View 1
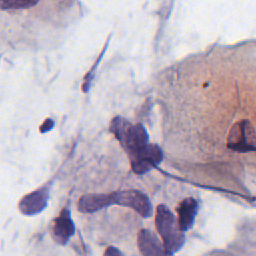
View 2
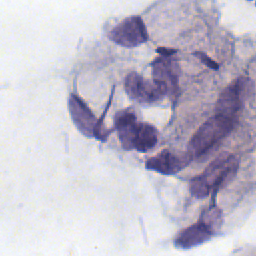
Papanicolaou-stained cervical smear at high power.
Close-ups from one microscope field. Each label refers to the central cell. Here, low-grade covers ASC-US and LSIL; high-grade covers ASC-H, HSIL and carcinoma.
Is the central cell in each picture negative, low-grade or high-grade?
View 1: negative (NILM)
View 2: negative (NILM)